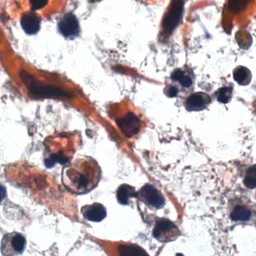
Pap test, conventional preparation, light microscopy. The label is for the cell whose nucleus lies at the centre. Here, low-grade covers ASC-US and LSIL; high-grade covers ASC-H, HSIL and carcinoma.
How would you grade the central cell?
Interpretation: high-grade (ASC-H or worse).